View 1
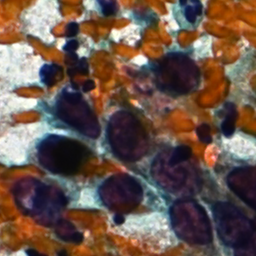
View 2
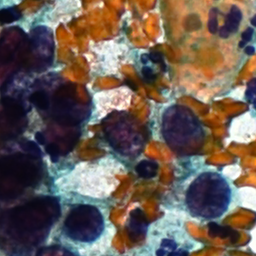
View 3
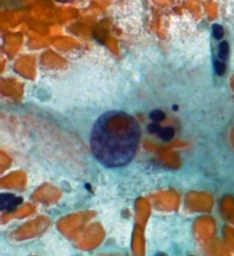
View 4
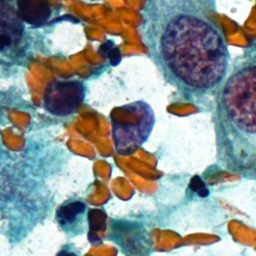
Conventional Pap smear, Papanicolaou stain, 40x objective.
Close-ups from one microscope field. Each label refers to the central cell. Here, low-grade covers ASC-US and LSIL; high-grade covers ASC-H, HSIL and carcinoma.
View 1: high-grade range, ASC-H to squamous cell carcinoma
View 2: high-grade range, ASC-H to squamous cell carcinoma
View 3: high-grade range, ASC-H to squamous cell carcinoma
View 4: high-grade range, ASC-H to squamous cell carcinoma